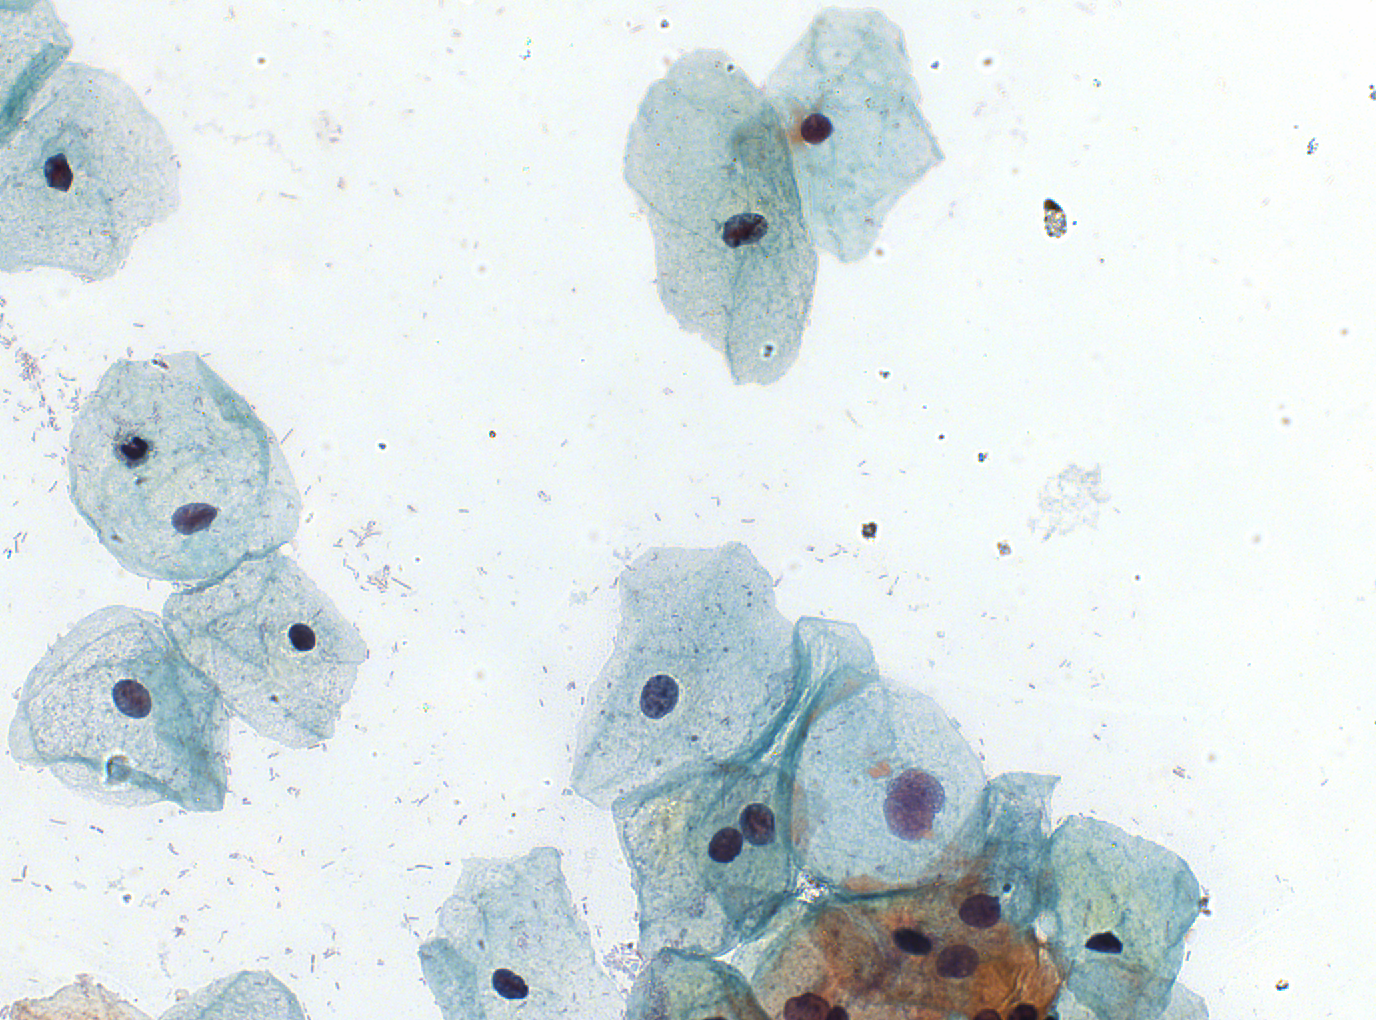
Pap test, conventional preparation, light microscopy.
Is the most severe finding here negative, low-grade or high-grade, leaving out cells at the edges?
Atypical or low-grade squamous change (ASC-US or LSIL).
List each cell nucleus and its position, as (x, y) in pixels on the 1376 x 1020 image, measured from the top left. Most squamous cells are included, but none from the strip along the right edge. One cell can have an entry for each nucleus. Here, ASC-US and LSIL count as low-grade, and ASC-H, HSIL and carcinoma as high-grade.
Low-grade: (924, 790); (910, 814)
Negative for intraepithelial lesion or malignancy (NILM): (819, 129); (62, 171); (735, 226); (197, 512); (294, 645); (662, 694); (139, 700); (768, 829); (718, 846); (983, 917); (905, 941); (1114, 947); (965, 961); (510, 975); (807, 1014)